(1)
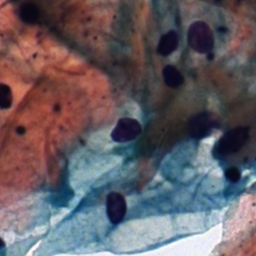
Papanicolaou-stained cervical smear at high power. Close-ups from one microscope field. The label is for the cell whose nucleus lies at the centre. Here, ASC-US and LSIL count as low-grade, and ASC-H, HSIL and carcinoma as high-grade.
Negative (NILM).
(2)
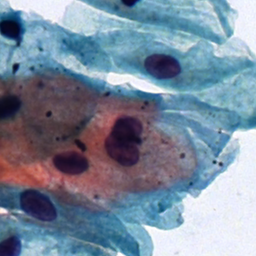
Classified as negative (NILM).
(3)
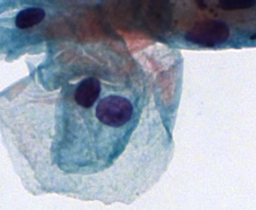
Seen here: negative (NILM).
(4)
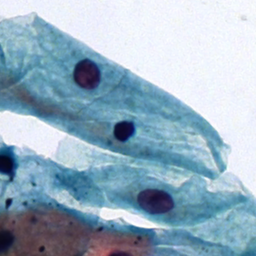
Classified as negative (NILM).
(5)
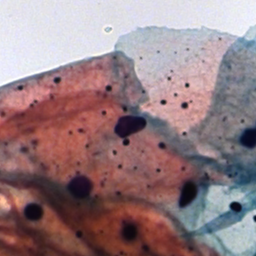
Interpretation: negative (NILM).